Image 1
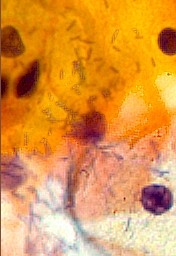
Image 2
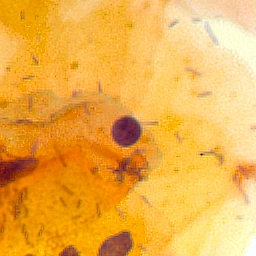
Conventional Pap smear, Papanicolaou stain, 40x objective.
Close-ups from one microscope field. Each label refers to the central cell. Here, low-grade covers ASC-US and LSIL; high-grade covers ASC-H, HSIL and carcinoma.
{"image_1": "NILM", "image_2": "NILM"}